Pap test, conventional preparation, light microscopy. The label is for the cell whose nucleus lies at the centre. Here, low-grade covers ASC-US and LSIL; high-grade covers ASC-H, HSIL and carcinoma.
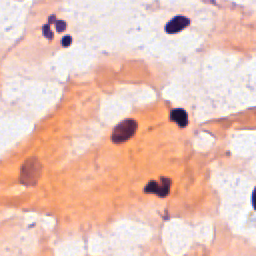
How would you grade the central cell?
Interpretation: negative for intraepithelial lesion or malignancy (NILM).